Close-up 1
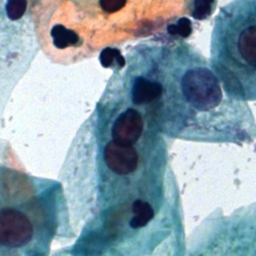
Papanicolaou-stained cervical smear at high power.
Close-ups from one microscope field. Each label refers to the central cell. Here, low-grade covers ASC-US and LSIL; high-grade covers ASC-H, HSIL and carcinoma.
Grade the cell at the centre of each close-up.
Classified as negative for intraepithelial lesion or malignancy (NILM).
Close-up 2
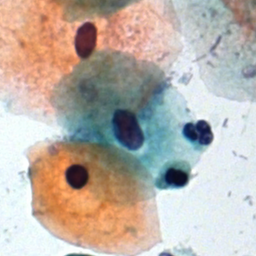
Classified as negative for intraepithelial lesion or malignancy (NILM).
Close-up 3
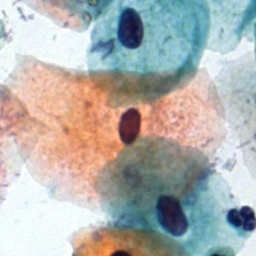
Read as negative for intraepithelial lesion or malignancy (NILM).